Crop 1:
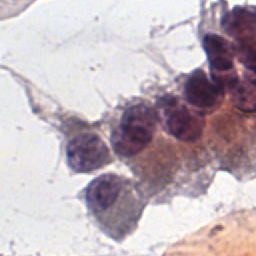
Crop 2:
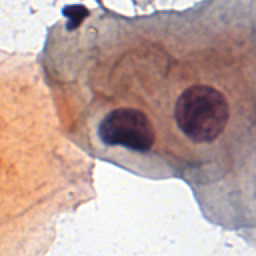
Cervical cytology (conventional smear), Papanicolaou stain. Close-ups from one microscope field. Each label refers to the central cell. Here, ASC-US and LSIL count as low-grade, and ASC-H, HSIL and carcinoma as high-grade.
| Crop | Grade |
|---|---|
| 1 | NILM |
| 2 | low-grade (ASC-US or LSIL) |